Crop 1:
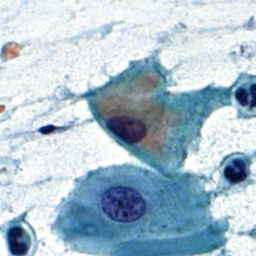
Conventional Pap smear, Papanicolaou stain, 40x objective.
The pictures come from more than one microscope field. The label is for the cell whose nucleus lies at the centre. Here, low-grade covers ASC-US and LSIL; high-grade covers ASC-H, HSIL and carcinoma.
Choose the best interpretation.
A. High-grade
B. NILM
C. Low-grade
C. Low-grade
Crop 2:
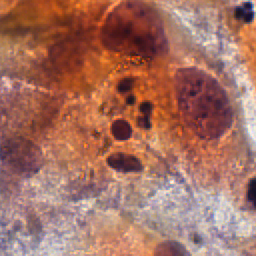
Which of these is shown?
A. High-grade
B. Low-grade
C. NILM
C. NILM
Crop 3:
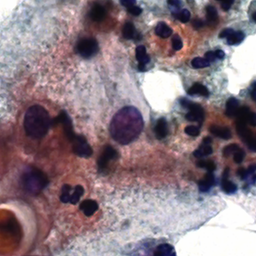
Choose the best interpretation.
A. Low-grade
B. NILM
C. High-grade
B. NILM